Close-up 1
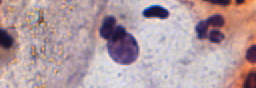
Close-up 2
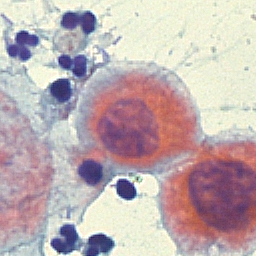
Cervical cytology (conventional smear), Papanicolaou stain.
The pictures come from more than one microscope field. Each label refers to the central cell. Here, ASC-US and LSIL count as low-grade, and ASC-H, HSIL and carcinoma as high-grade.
{"close-up_1": "NILM", "close-up_2": "high-grade"}